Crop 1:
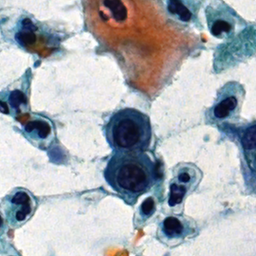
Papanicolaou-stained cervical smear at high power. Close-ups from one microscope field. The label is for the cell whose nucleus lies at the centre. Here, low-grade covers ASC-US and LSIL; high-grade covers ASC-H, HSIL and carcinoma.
Interpretation: high-grade (ASC-H or worse).
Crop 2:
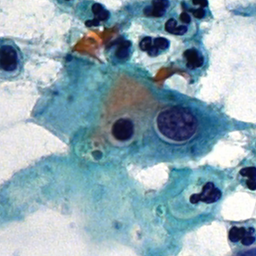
Negative (NILM).